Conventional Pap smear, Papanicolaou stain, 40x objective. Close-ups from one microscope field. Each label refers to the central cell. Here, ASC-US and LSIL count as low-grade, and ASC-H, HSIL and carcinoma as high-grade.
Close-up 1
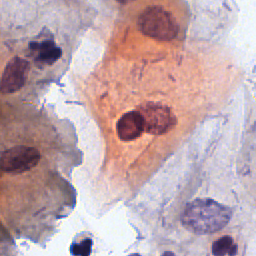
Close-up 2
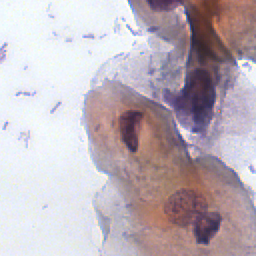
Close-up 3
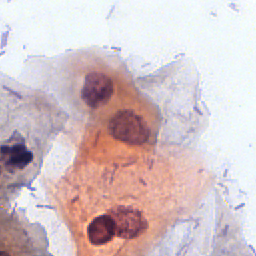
{"close-up_1": "NILM", "close-up_2": "low-grade", "close-up_3": "low-grade"}